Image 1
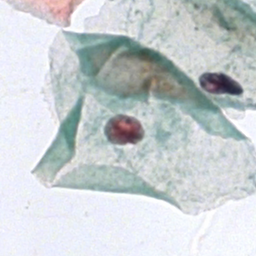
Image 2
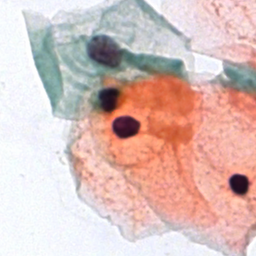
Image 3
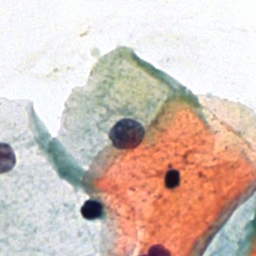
Pap test, conventional preparation, light microscopy.
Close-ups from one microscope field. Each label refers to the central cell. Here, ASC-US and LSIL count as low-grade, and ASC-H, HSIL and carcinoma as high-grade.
Image 1: negative for intraepithelial lesion or malignancy (NILM)
Image 2: negative for intraepithelial lesion or malignancy (NILM)
Image 3: negative for intraepithelial lesion or malignancy (NILM)